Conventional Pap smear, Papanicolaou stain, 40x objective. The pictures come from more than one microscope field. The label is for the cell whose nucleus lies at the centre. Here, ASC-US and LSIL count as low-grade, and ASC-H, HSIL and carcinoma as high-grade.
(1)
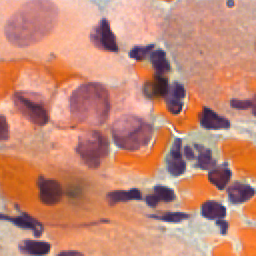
Grade: negative for intraepithelial lesion or malignancy (NILM)
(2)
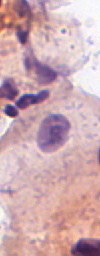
Grade: negative for intraepithelial lesion or malignancy (NILM)
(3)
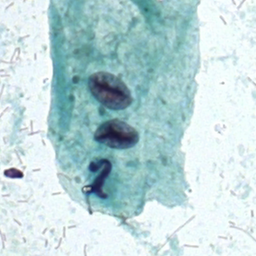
Grade: negative for intraepithelial lesion or malignancy (NILM)